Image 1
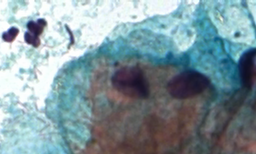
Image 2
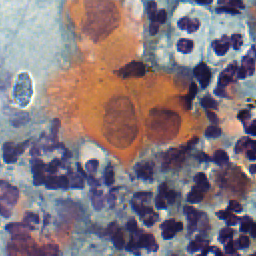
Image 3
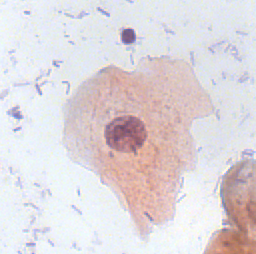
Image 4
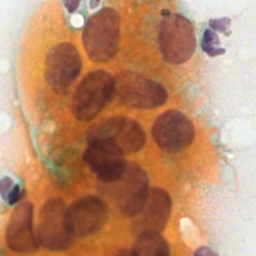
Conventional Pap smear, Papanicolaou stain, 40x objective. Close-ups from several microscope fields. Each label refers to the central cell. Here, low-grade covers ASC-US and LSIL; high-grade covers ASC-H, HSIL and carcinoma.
Image 1: NILM
Image 2: NILM
Image 3: NILM
Image 4: high-grade range, ASC-H to squamous cell carcinoma